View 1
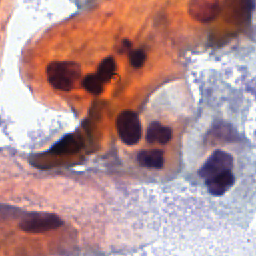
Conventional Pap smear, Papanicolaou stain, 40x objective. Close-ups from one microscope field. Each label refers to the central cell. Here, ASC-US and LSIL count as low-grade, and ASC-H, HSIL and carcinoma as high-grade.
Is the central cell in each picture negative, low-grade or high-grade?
Classified as negative (NILM).
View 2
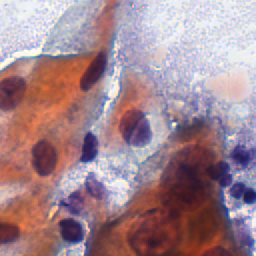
Negative (NILM).
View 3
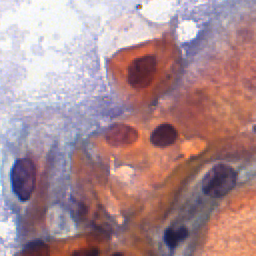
Seen here: negative (NILM).